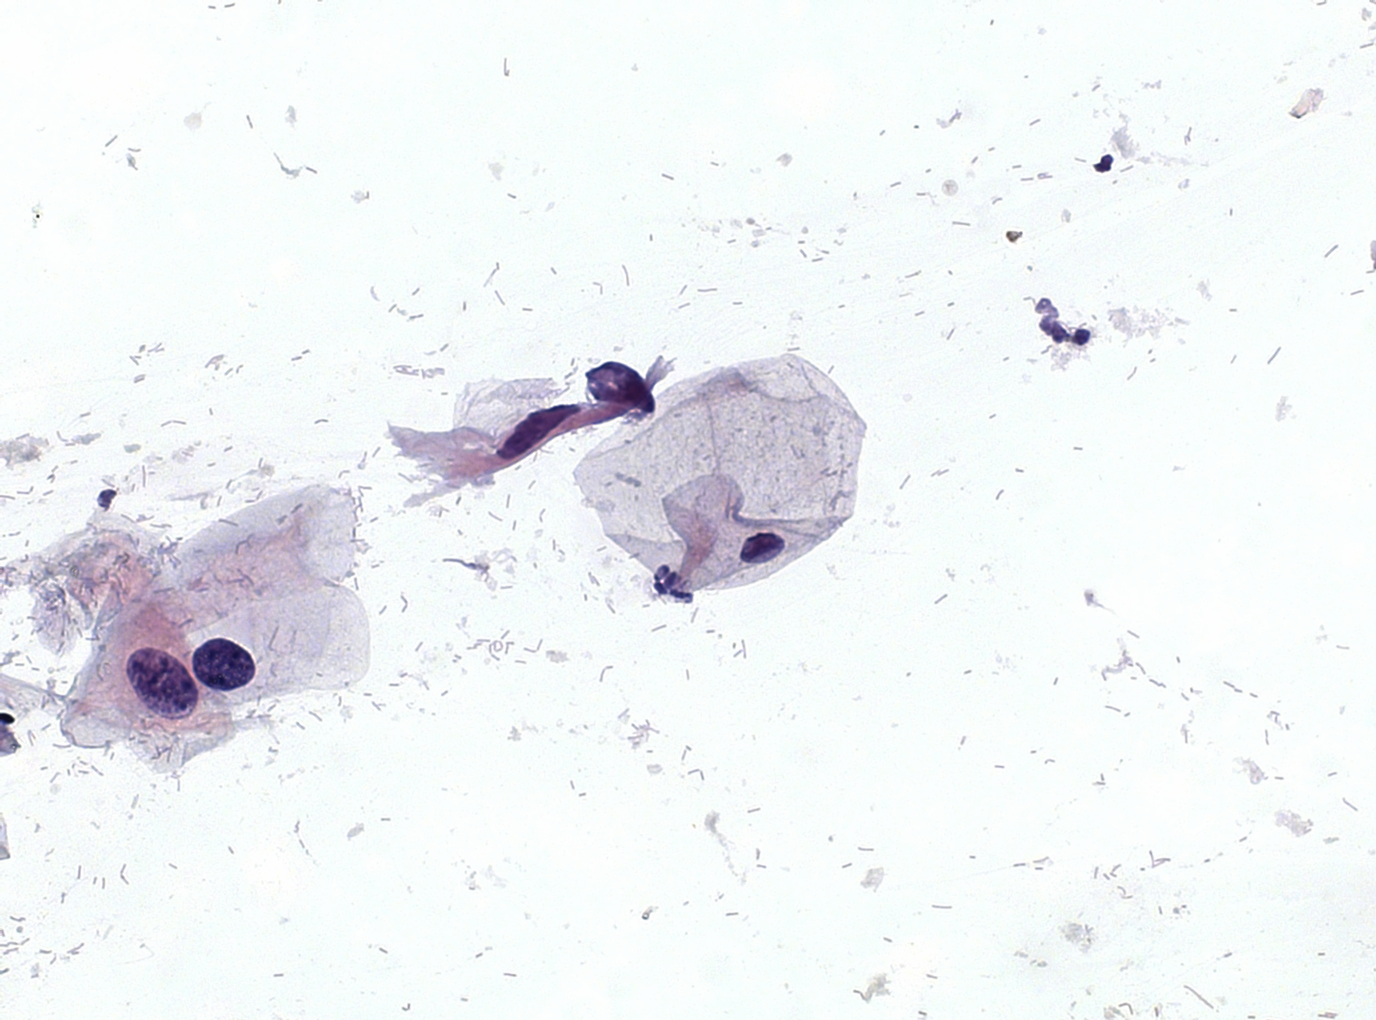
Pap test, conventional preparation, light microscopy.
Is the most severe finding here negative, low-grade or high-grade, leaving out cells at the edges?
Low-grade (ASC-US or LSIL).
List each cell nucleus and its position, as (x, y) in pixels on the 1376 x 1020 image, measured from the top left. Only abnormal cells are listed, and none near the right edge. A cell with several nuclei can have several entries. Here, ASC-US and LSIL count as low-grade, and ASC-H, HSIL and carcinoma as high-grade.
1. Low-grade range, ASC-US to LSIL: (617, 380)
2. Low-grade range, ASC-US to LSIL: (530, 425)
3. Low-grade range, ASC-US to LSIL: (223, 663)
4. Low-grade range, ASC-US to LSIL: (160, 681)